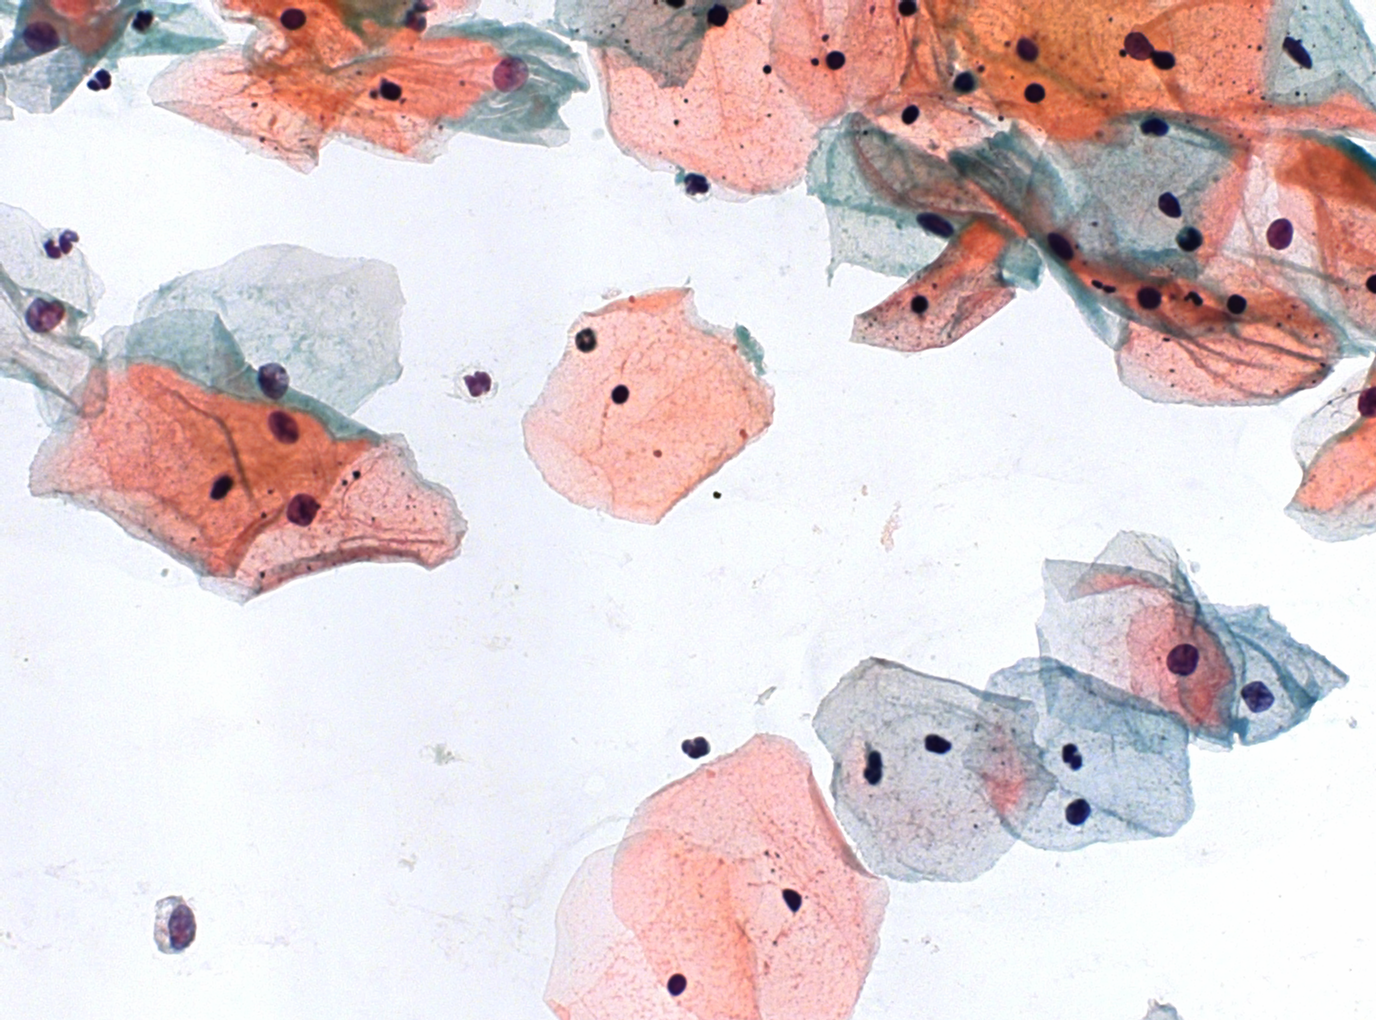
Papanicolaou-stained cervical smear at high power.
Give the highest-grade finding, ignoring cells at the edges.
Negative for intraepithelial lesion or malignancy (NILM).
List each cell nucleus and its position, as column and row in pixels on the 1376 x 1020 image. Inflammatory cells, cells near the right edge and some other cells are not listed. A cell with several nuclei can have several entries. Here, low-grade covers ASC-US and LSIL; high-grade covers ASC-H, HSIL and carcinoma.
NILM: column 719, row 13; column 295, row 19; column 42, row 35; column 1140, row 44; column 1027, row 47; column 1168, row 58; column 840, row 59; column 514, row 73; column 393, row 89; column 1038, row 94; column 908, row 116; column 1172, row 206; column 941, row 225; column 1065, row 246; column 1153, row 298; column 1244, row 301; column 919, row 302; column 42, row 312; column 277, row 376; column 626, row 394; column 294, row 419; column 223, row 488; column 306, row 510; column 1182, row 655; column 1257, row 694; column 937, row 739; column 1080, row 808; column 795, row 896; column 678, row 979